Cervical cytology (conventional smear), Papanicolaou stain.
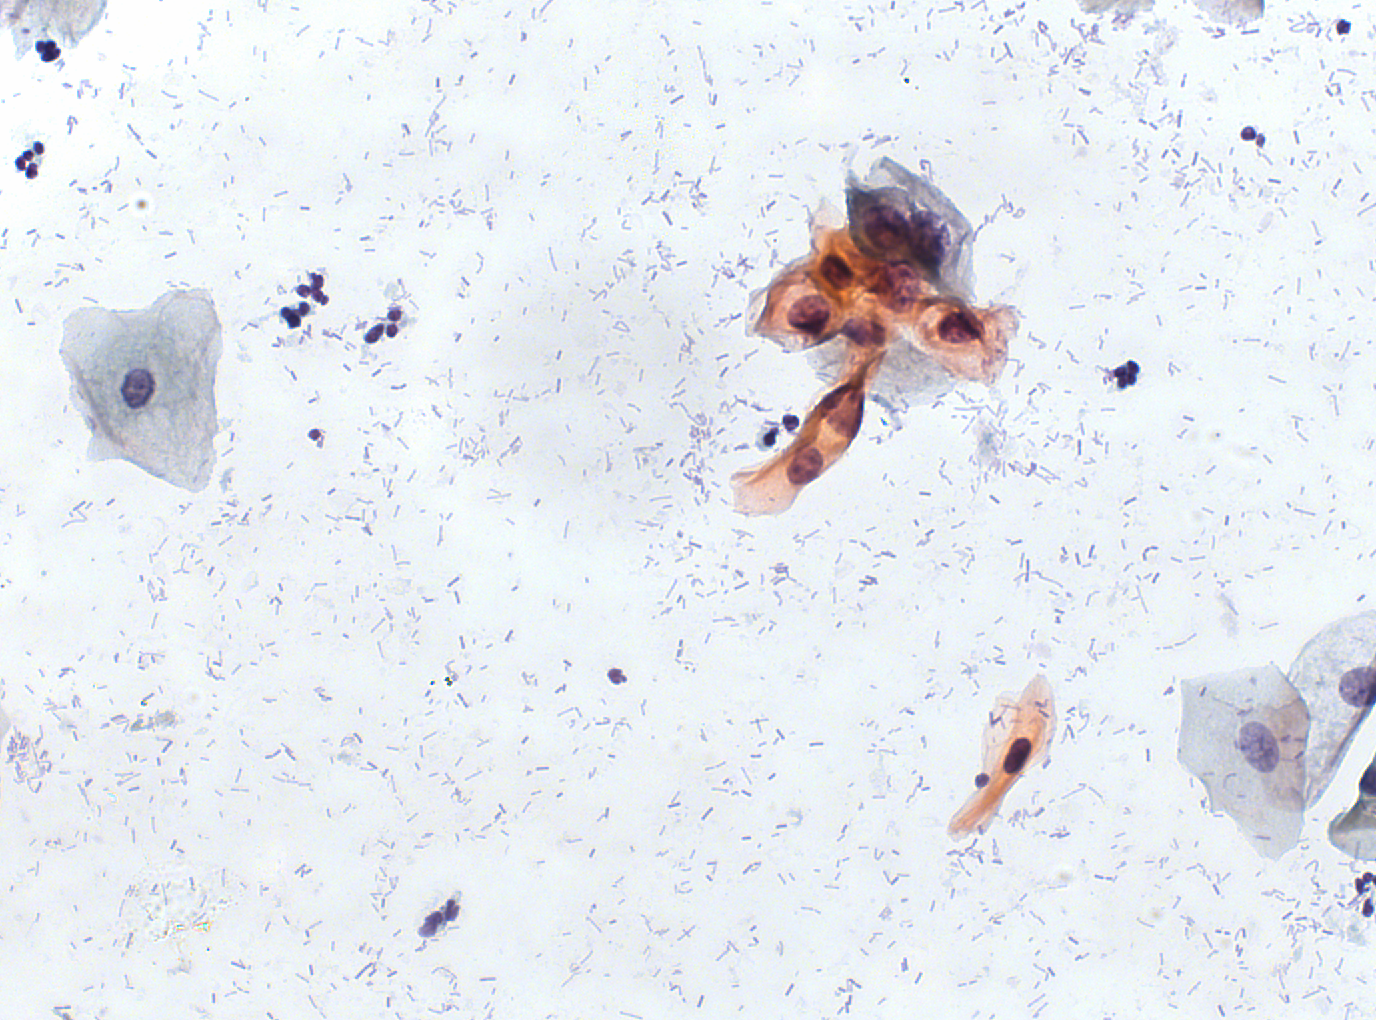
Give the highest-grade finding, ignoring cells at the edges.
Atypical or low-grade squamous change (ASC-US or LSIL).
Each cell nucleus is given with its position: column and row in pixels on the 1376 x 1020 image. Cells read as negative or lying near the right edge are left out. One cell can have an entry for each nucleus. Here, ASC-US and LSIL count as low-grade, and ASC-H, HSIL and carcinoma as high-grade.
1. Low-grade: column 892, row 223
2. Low-grade: column 927, row 239
3. Low-grade: column 838, row 272
4. Low-grade: column 895, row 284
5. Low-grade: column 812, row 315
6. Low-grade: column 857, row 325
7. Low-grade: column 955, row 327
8. Low-grade: column 840, row 408
9. Low-grade: column 808, row 470